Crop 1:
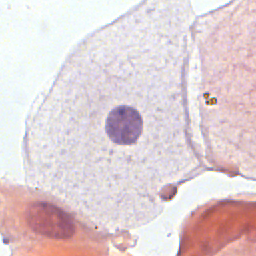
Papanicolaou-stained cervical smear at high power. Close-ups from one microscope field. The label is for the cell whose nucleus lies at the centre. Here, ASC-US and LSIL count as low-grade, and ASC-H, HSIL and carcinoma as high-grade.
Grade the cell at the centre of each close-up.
Read as negative for intraepithelial lesion or malignancy (NILM).
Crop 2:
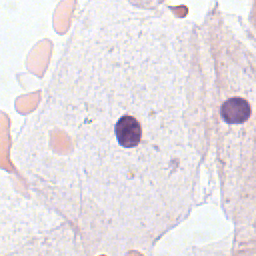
Seen here: negative for intraepithelial lesion or malignancy (NILM).
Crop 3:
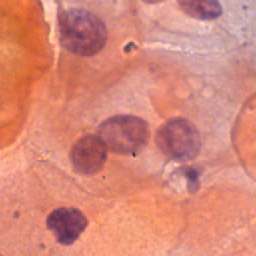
Read as low-grade.
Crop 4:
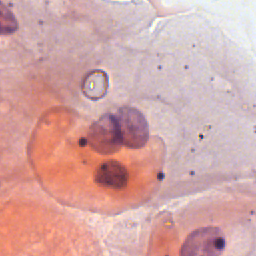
Classified as low-grade.
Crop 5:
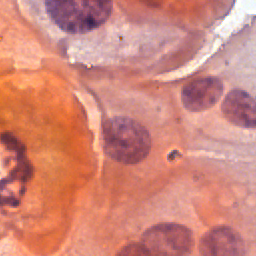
Classified as low-grade.